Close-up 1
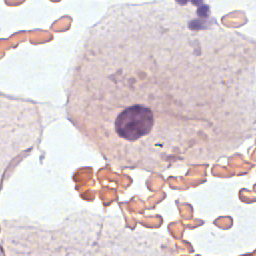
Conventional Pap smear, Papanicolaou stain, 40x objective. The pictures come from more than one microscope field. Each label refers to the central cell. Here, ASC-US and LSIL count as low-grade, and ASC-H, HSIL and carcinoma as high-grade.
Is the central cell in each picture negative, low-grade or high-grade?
Classified as negative for intraepithelial lesion or malignancy (NILM).
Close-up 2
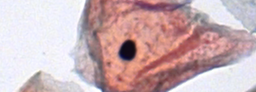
Negative for intraepithelial lesion or malignancy (NILM).
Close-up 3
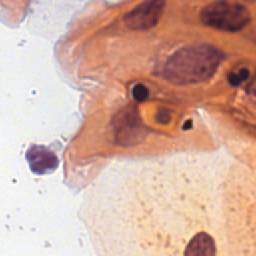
Seen here: low-grade (ASC-US or LSIL).
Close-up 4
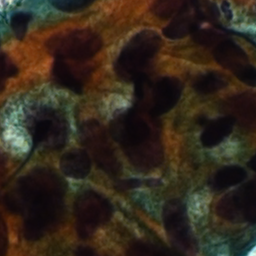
Classified as high-grade.
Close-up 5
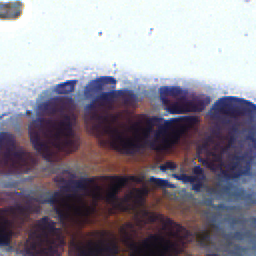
High-grade.
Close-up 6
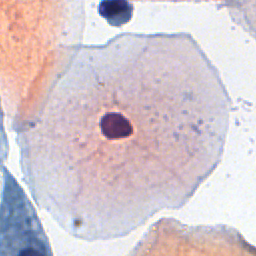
Classified as negative for intraepithelial lesion or malignancy (NILM).